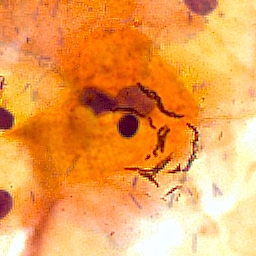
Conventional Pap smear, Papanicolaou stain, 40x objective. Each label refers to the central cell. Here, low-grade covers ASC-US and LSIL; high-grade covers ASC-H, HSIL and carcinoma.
Interpretation: negative for intraepithelial lesion or malignancy (NILM).